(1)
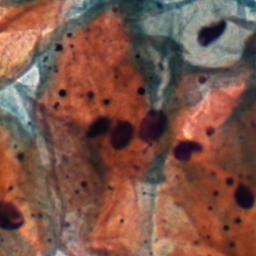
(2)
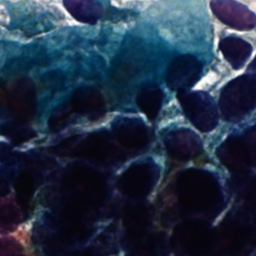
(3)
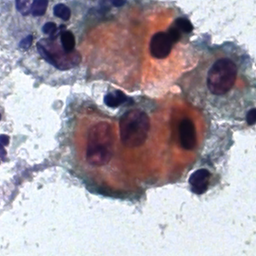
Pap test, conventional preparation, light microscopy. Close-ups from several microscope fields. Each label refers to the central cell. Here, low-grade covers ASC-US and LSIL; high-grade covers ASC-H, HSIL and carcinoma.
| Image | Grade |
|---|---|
| 1 | negative (NILM) |
| 2 | high-grade squamous abnormality (ASC-H, HSIL or carcinoma) |
| 3 | negative (NILM) |